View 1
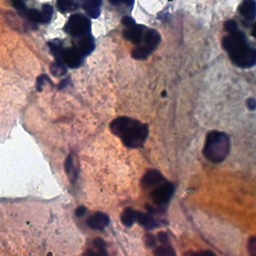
Papanicolaou-stained cervical smear at high power.
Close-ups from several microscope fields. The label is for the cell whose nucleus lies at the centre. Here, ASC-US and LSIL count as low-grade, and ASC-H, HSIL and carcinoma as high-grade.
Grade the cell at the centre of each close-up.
Seen here: negative (NILM).
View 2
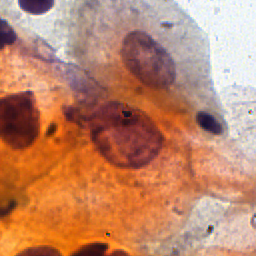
Read as low-grade.
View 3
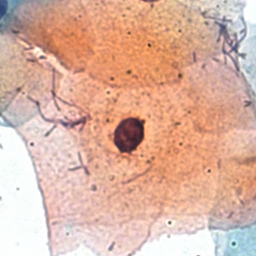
Seen here: negative (NILM).
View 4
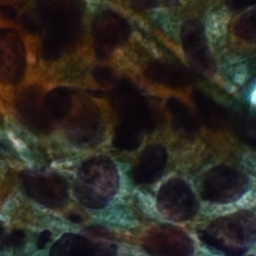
Seen here: high-grade (ASC-H or worse).
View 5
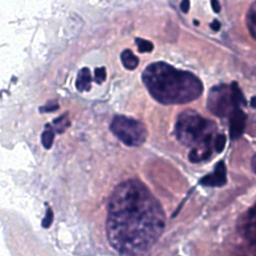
Classified as low-grade.